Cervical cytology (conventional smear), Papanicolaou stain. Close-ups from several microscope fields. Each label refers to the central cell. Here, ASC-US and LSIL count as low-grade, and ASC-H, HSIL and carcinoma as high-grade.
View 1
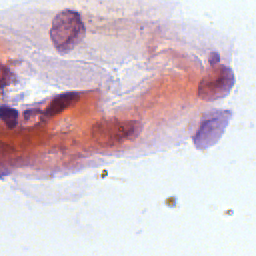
Classified as atypical or low-grade squamous change (ASC-US or LSIL).
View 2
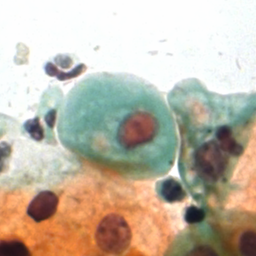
NILM.